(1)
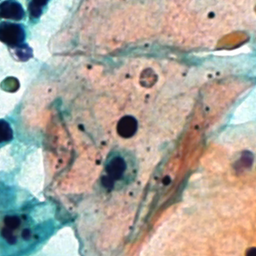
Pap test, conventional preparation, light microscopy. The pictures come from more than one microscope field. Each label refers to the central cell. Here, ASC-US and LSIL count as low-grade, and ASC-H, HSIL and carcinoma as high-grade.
Grade: negative (NILM)
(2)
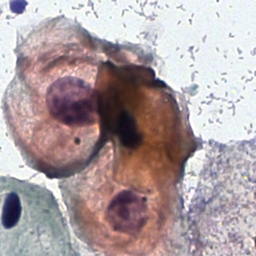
Grade: low-grade range, ASC-US to LSIL
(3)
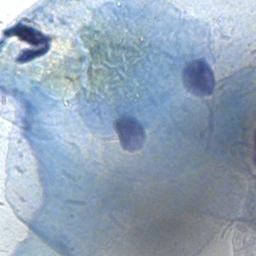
Grade: negative (NILM)